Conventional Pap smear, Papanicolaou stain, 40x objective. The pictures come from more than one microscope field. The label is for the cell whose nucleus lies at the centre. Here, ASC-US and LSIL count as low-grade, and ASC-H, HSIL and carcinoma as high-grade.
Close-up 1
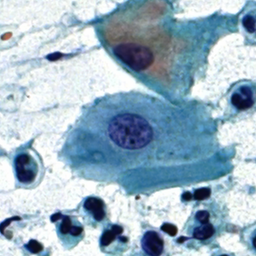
Interpretation: low-grade (ASC-US or LSIL).
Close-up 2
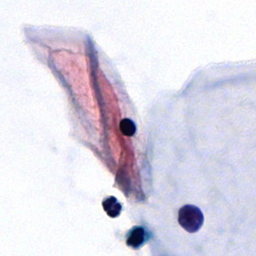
NILM.
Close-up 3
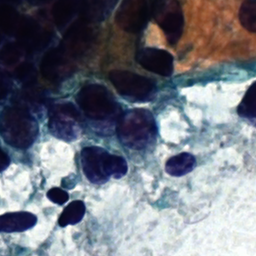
High-grade range, ASC-H to squamous cell carcinoma.
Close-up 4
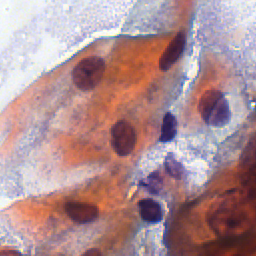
NILM.
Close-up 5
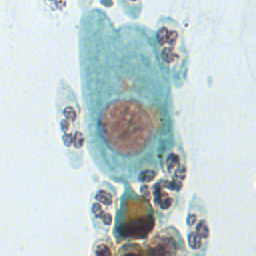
Interpretation: low-grade (ASC-US or LSIL).